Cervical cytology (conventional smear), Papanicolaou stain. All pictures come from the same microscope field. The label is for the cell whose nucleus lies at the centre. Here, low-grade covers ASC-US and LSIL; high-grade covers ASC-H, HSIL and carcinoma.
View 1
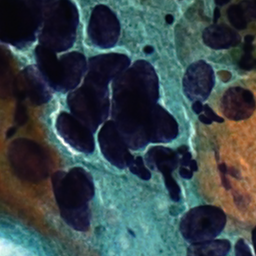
Classified as high-grade squamous abnormality (ASC-H, HSIL or carcinoma).
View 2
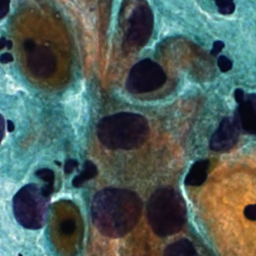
Read as high-grade squamous abnormality (ASC-H, HSIL or carcinoma).
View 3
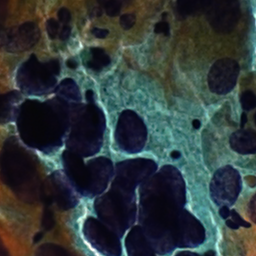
Read as high-grade squamous abnormality (ASC-H, HSIL or carcinoma).
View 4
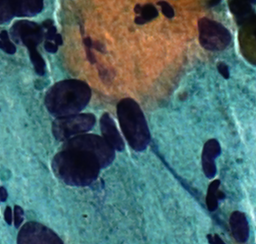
Interpretation: high-grade squamous abnormality (ASC-H, HSIL or carcinoma).
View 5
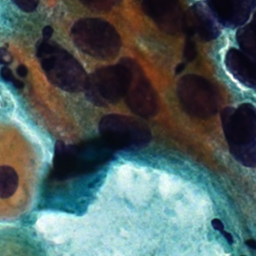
Read as high-grade squamous abnormality (ASC-H, HSIL or carcinoma).
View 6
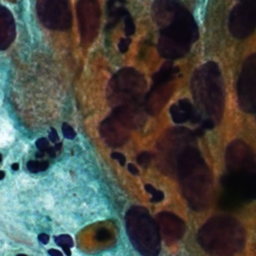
High-grade squamous abnormality (ASC-H, HSIL or carcinoma).